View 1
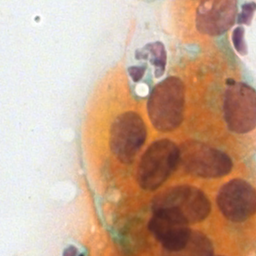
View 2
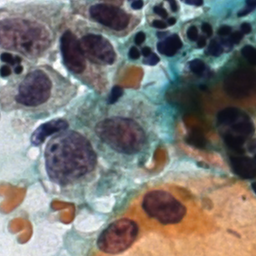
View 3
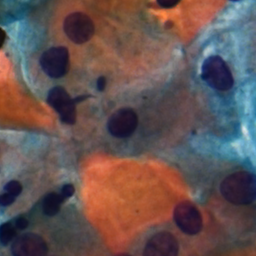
Papanicolaou-stained cervical smear at high power.
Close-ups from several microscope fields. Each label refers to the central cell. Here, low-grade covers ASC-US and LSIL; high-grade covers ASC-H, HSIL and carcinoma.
View 1: high-grade
View 2: high-grade
View 3: NILM